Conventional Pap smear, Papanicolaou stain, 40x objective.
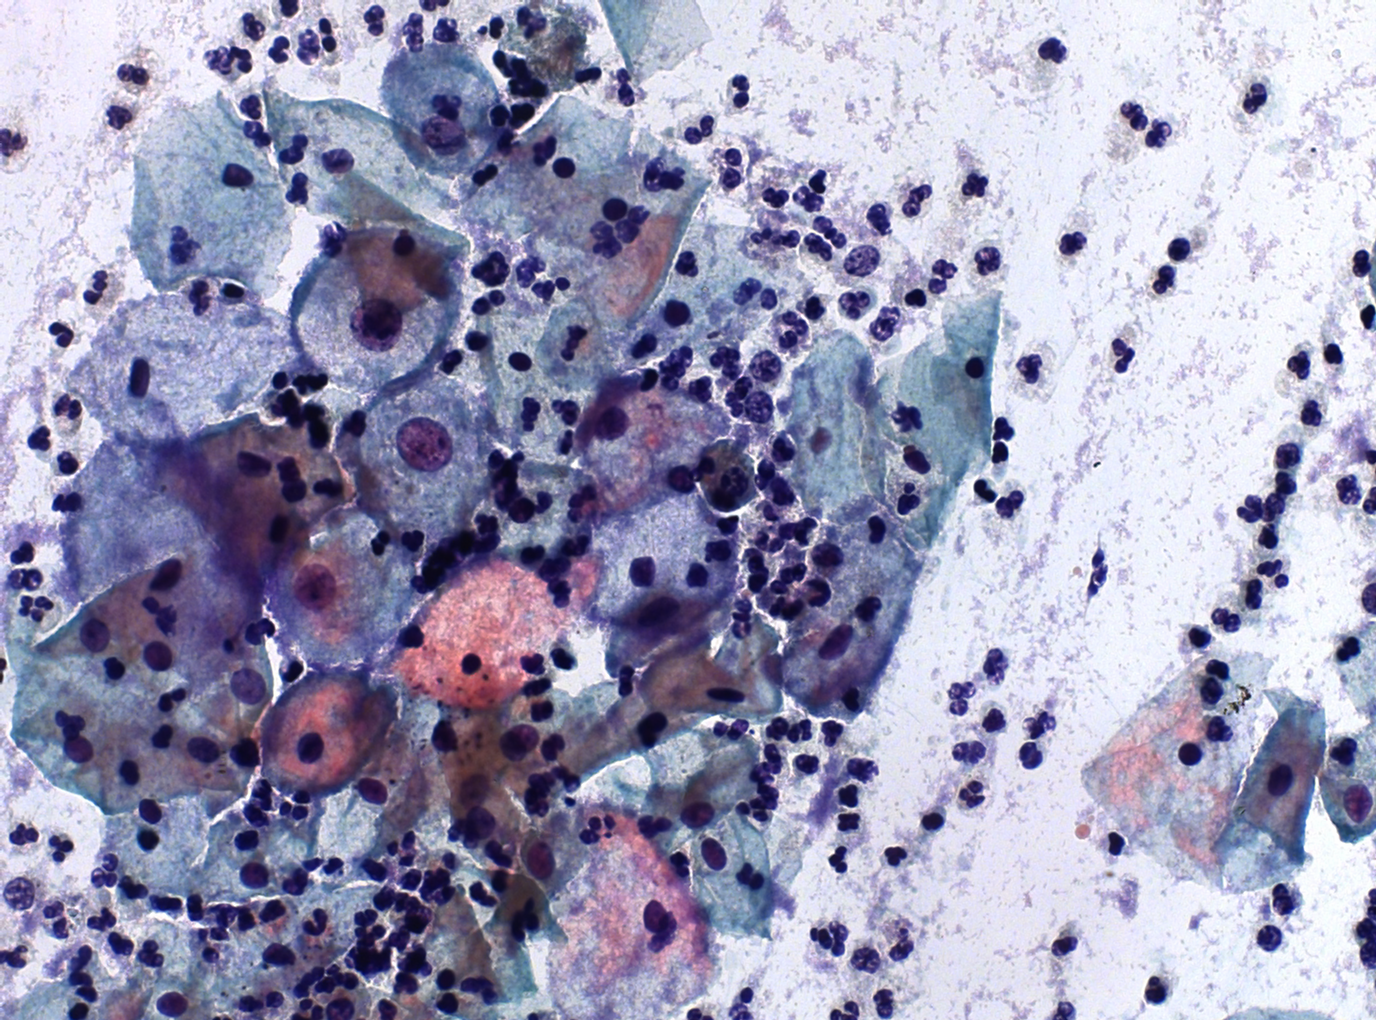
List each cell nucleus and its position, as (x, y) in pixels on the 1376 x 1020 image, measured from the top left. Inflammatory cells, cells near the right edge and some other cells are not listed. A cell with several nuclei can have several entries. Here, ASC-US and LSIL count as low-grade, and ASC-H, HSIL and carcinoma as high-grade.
Low-grade: (374, 321); (425, 441)
Negative for intraepithelial lesion or malignancy (NILM): (441, 132); (334, 158); (563, 164); (236, 176); (619, 203); (403, 242); (522, 362); (979, 367); (143, 371); (614, 421); (253, 460); (297, 487); (524, 509); (284, 525); (646, 571); (166, 581); (314, 585); (658, 608); (96, 640); (832, 640); (167, 653); (476, 667); (259, 677); (722, 693); (654, 728); (520, 736); (444, 738); (299, 743); (208, 749); (1191, 751); (91, 752); (378, 792); (698, 809); (475, 825); (147, 833); (715, 851); (536, 863); (259, 869); (655, 913); (281, 952); (445, 979); (172, 1001); (339, 1010)
Most severe finding listed: atypical or low-grade squamous change (ASC-US or LSIL).